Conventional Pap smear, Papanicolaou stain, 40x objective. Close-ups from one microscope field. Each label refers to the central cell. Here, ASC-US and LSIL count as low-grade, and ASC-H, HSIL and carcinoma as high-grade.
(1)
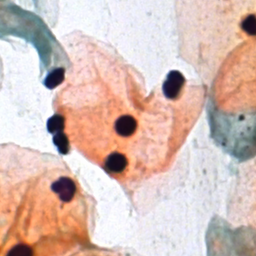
Read as NILM.
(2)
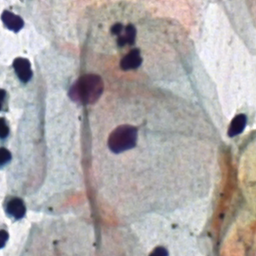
Classified as NILM.
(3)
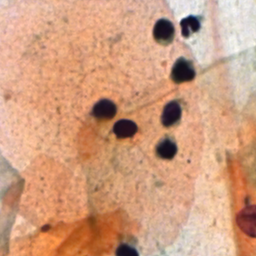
Read as NILM.
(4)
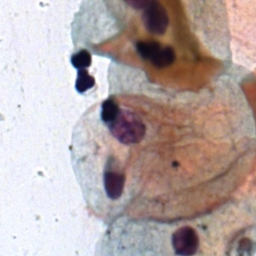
Classified as NILM.
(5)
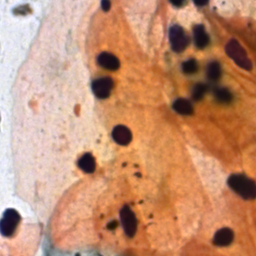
Interpretation: NILM.
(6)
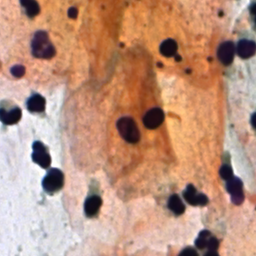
Read as NILM.
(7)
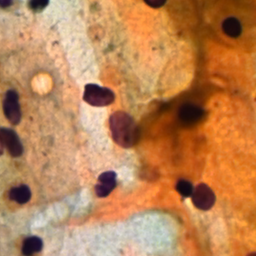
Interpretation: NILM.
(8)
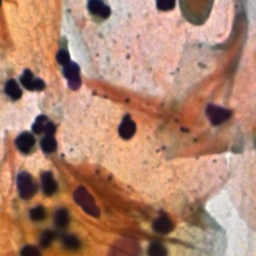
Interpretation: NILM.